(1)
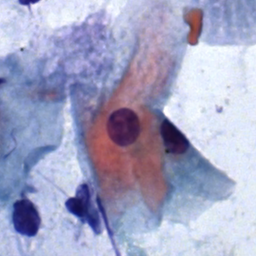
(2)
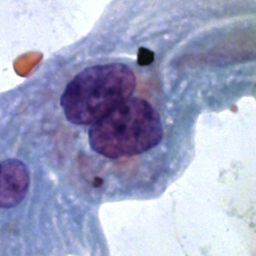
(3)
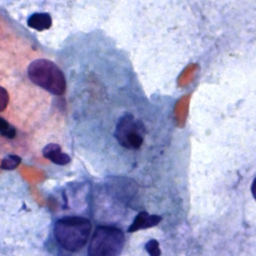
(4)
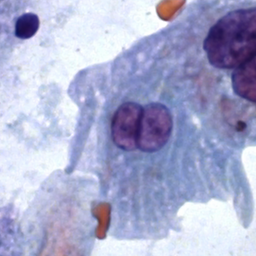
Papanicolaou-stained cervical smear at high power.
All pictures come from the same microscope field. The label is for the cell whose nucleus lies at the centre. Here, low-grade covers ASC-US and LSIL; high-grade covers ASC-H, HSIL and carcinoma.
Image 1: NILM
Image 2: low-grade range, ASC-US to LSIL
Image 3: NILM
Image 4: low-grade range, ASC-US to LSIL